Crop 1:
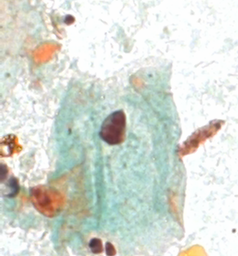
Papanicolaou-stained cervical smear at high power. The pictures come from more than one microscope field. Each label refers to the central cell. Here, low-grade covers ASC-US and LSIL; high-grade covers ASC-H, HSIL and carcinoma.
Grade: NILM
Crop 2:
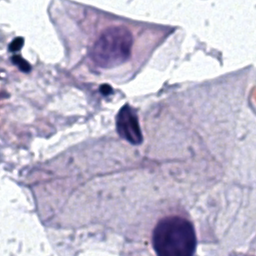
Grade: NILM
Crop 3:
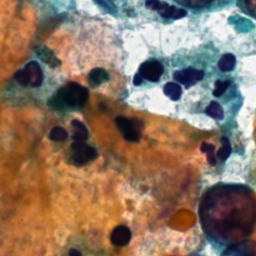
Grade: NILM
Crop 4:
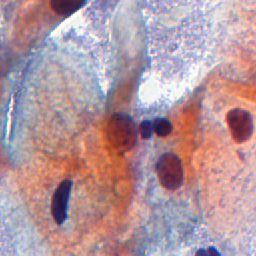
Grade: NILM
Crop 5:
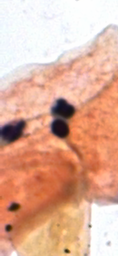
Grade: NILM
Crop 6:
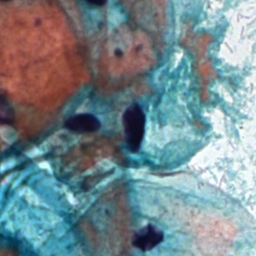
Grade: NILM